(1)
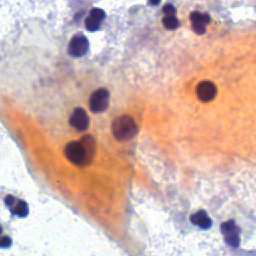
Pap test, conventional preparation, light microscopy.
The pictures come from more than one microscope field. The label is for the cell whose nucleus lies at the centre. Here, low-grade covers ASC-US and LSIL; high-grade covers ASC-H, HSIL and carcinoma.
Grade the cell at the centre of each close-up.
Interpretation: negative (NILM).
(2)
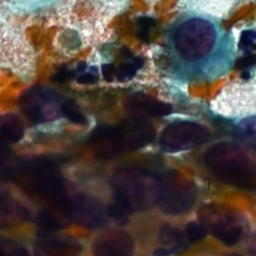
Seen here: high-grade (ASC-H or worse).